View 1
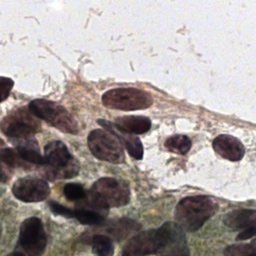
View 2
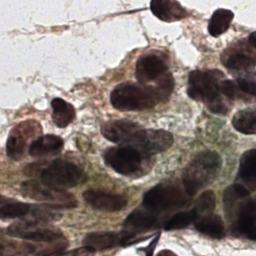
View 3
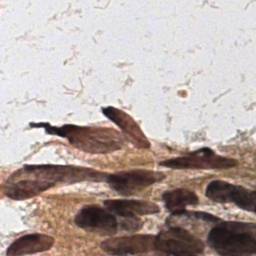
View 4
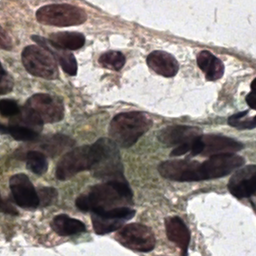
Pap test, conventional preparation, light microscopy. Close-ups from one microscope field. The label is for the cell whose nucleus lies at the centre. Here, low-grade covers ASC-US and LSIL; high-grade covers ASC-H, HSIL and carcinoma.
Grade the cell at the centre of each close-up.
View 1: high-grade (ASC-H or worse)
View 2: high-grade (ASC-H or worse)
View 3: high-grade (ASC-H or worse)
View 4: high-grade (ASC-H or worse)